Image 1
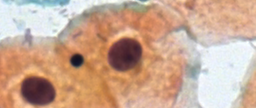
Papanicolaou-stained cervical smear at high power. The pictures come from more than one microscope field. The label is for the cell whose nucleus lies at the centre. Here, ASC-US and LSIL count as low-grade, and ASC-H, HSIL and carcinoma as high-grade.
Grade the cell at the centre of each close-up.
Interpretation: negative (NILM).
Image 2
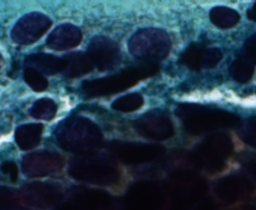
High-grade (ASC-H or worse).